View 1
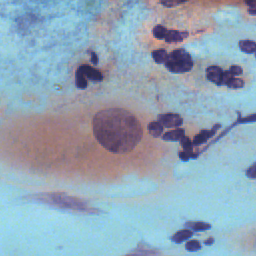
Cervical cytology (conventional smear), Papanicolaou stain.
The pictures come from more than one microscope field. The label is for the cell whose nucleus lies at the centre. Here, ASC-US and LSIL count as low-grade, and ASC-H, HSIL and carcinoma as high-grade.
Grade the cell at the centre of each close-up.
Interpretation: negative (NILM).
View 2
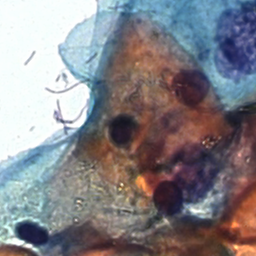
Classified as negative (NILM).
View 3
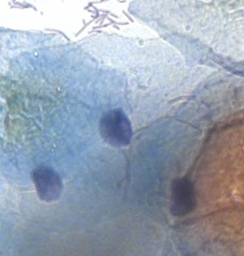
Seen here: negative (NILM).
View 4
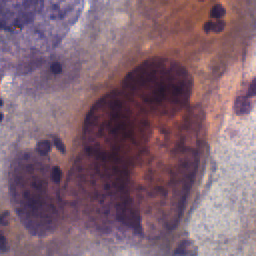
Interpretation: low-grade range, ASC-US to LSIL.